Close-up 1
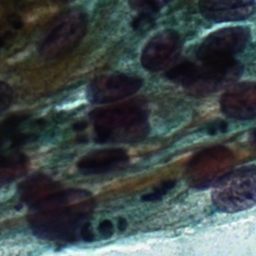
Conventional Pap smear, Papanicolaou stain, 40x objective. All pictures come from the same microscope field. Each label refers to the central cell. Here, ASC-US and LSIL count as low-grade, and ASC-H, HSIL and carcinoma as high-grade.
Interpretation: high-grade.
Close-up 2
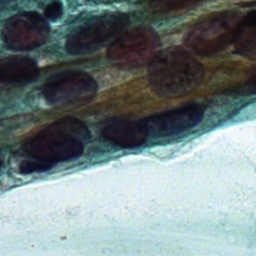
Classified as high-grade.
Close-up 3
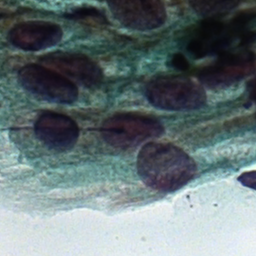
Read as high-grade.
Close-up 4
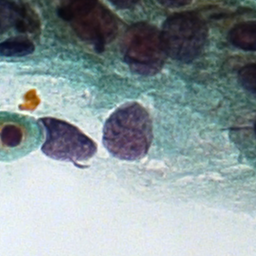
Classified as high-grade.
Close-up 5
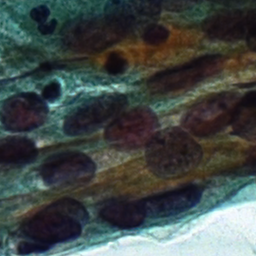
Read as high-grade.